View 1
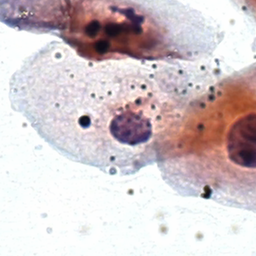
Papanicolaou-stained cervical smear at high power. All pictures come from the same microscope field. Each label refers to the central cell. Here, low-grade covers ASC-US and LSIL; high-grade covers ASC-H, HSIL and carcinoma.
Classified as NILM.
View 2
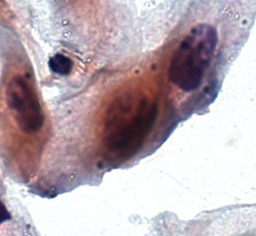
Seen here: low-grade range, ASC-US to LSIL.
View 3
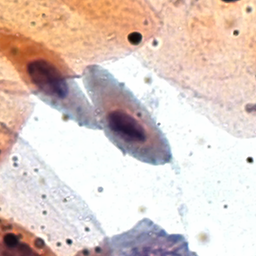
Classified as NILM.
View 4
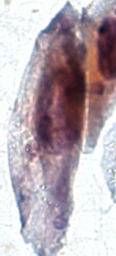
Classified as low-grade range, ASC-US to LSIL.
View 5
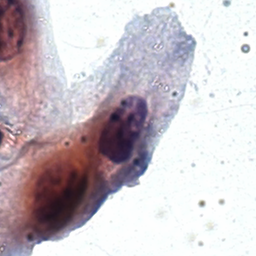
Classified as low-grade range, ASC-US to LSIL.